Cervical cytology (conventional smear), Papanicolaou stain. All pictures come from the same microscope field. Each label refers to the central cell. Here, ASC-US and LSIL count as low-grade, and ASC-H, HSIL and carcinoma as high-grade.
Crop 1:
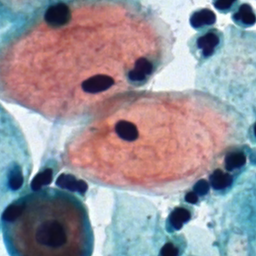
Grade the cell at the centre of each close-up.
NILM.
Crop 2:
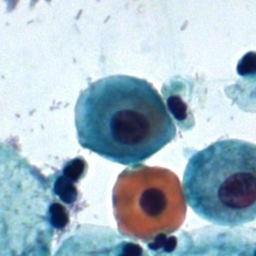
NILM.
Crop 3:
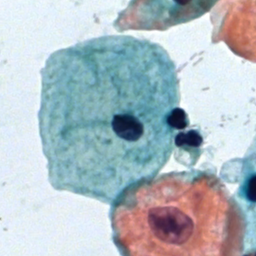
Classified as NILM.
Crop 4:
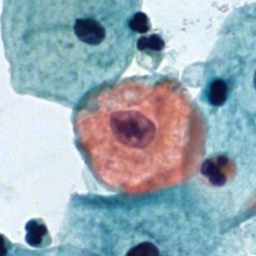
Seen here: NILM.